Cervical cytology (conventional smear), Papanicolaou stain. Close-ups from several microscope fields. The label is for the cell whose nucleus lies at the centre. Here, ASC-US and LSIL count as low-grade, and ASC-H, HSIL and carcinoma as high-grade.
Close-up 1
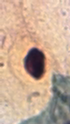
Interpretation: NILM.
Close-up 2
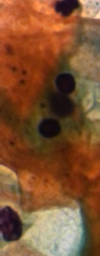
NILM.
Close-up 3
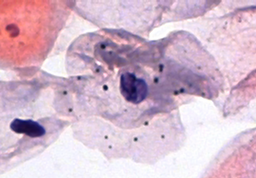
NILM.
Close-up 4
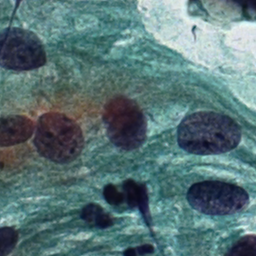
Read as low-grade.
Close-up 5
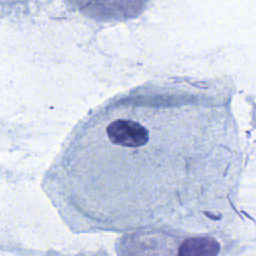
Read as NILM.
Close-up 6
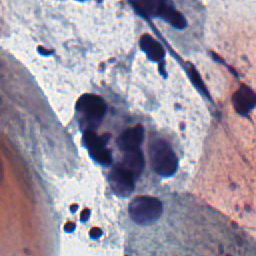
Seen here: NILM.
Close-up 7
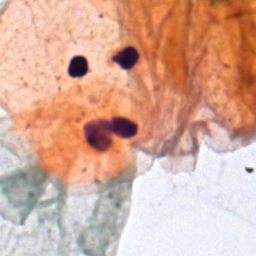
Read as NILM.
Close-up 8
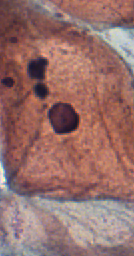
Interpretation: NILM.